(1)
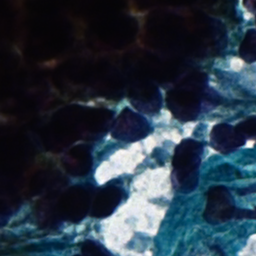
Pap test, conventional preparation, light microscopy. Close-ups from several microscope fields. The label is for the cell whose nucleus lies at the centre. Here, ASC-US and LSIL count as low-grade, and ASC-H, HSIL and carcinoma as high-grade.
Grade: high-grade range, ASC-H to squamous cell carcinoma
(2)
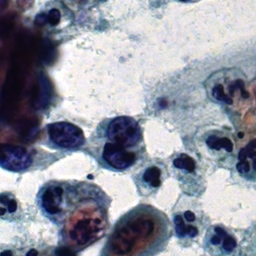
Grade: high-grade range, ASC-H to squamous cell carcinoma
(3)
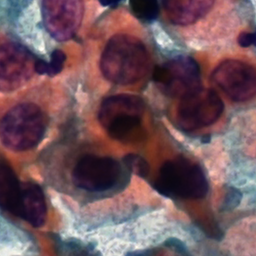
Grade: high-grade range, ASC-H to squamous cell carcinoma